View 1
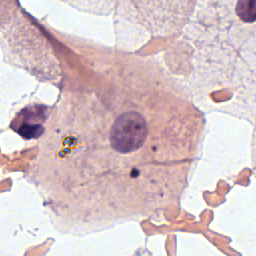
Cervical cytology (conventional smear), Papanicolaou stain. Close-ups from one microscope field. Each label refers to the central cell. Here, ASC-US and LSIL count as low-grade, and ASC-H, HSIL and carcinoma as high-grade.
Grade: NILM
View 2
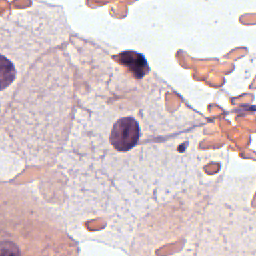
Grade: NILM
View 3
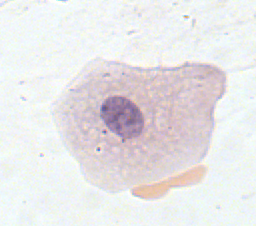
Grade: NILM